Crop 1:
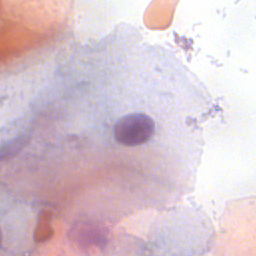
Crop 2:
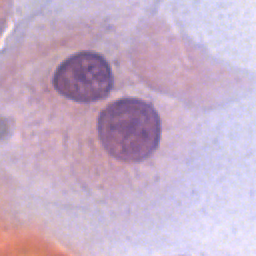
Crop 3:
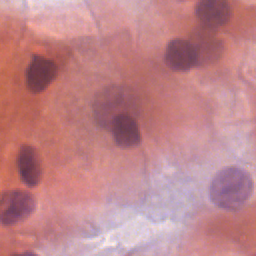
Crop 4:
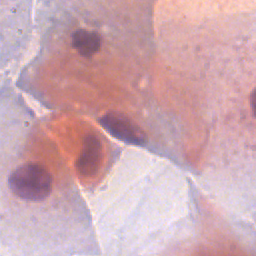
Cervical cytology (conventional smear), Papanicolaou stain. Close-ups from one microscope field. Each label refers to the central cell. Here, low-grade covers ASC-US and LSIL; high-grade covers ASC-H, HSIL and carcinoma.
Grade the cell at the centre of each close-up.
Crop 1: negative for intraepithelial lesion or malignancy (NILM)
Crop 2: low-grade
Crop 3: negative for intraepithelial lesion or malignancy (NILM)
Crop 4: negative for intraepithelial lesion or malignancy (NILM)